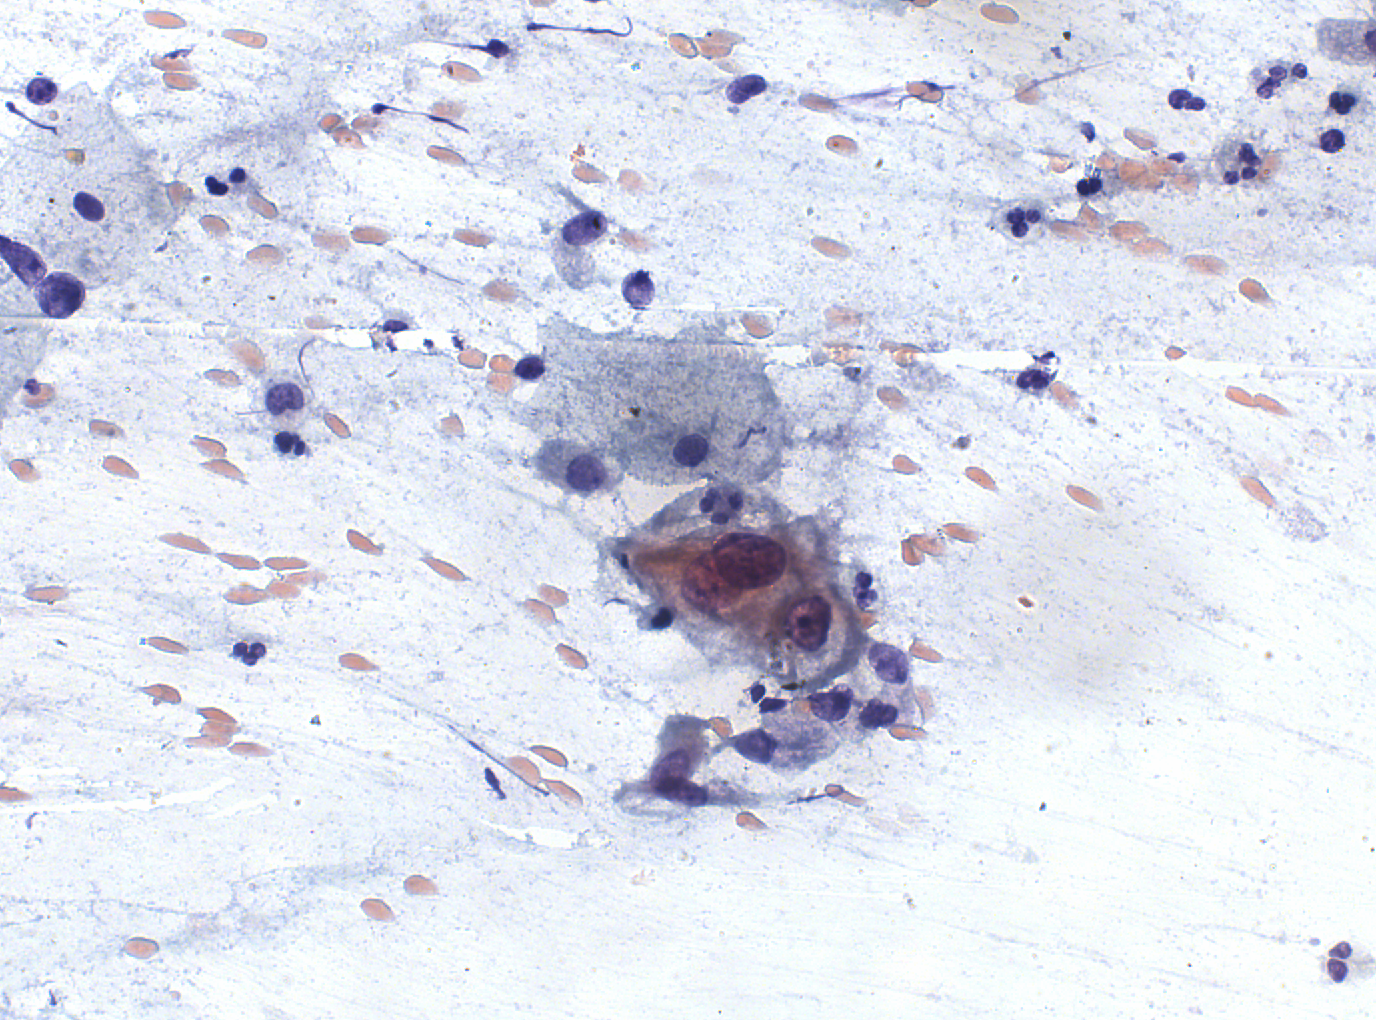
Conventional Pap smear, Papanicolaou stain, 40x objective.
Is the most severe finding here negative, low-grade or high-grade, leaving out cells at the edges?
Low-grade range, ASC-US to LSIL.
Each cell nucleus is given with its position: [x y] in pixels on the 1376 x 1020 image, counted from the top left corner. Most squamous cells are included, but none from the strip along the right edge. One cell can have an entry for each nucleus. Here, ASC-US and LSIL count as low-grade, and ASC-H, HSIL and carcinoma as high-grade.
NILM at [93 204]
NILM at [693 451]
NILM at [583 478]
Low-grade at [745 564]
Low-grade at [719 582]
Low-grade at [807 623]
NILM at [887 654]
NILM at [828 696]
NILM at [877 709]
NILM at [765 739]
NILM at [680 759]
NILM at [688 785]
Listed nuclei by grade: 9 NILM and 3 low-grade.